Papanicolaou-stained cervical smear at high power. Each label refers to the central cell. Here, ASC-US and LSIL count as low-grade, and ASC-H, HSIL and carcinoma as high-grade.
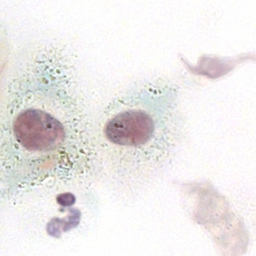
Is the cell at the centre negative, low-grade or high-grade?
Classified as high-grade.